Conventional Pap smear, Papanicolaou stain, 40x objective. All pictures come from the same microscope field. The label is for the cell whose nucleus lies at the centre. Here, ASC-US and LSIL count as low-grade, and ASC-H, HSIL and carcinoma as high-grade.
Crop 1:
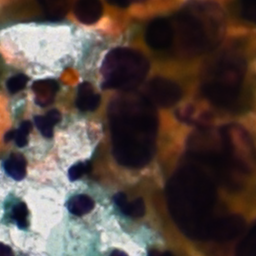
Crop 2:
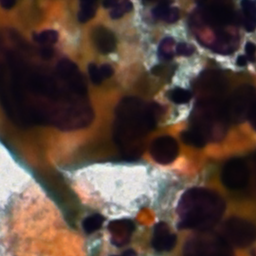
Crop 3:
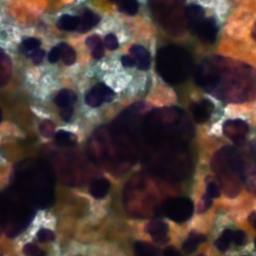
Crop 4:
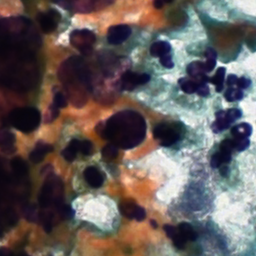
Crop 1: high-grade
Crop 2: high-grade
Crop 3: high-grade
Crop 4: high-grade